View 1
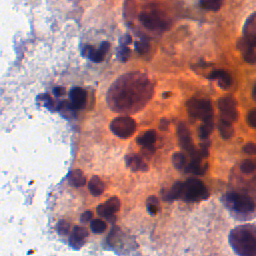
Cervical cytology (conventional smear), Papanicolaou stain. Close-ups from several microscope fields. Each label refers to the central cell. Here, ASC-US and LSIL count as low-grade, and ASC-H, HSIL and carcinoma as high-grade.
Seen here: negative for intraepithelial lesion or malignancy (NILM).
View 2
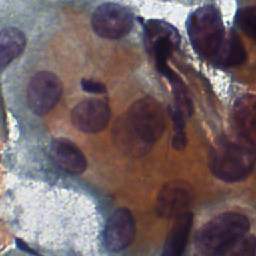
Interpretation: low-grade.
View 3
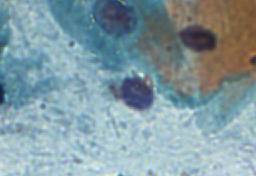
Negative for intraepithelial lesion or malignancy (NILM).
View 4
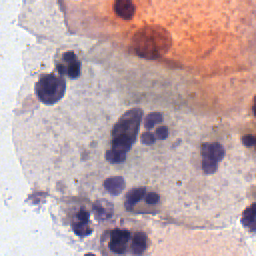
Seen here: negative for intraepithelial lesion or malignancy (NILM).
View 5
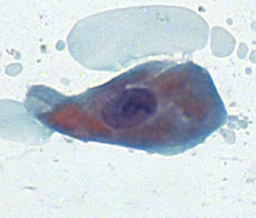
Seen here: low-grade.
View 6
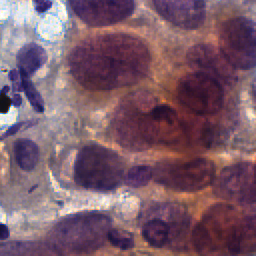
High-grade squamous abnormality (ASC-H, HSIL or carcinoma).
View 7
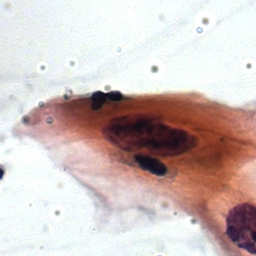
Classified as low-grade.
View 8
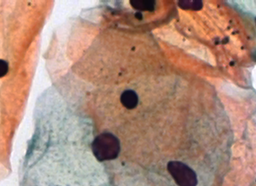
Negative for intraepithelial lesion or malignancy (NILM).